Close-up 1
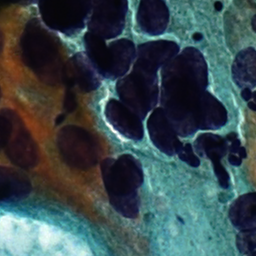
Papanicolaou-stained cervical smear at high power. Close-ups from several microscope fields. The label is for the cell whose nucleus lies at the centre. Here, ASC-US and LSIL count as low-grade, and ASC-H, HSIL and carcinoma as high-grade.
Interpretation: high-grade.
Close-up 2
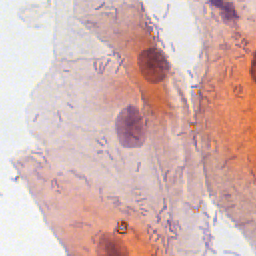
Classified as NILM.
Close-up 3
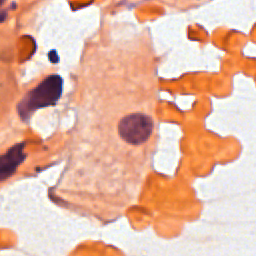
Interpretation: NILM.